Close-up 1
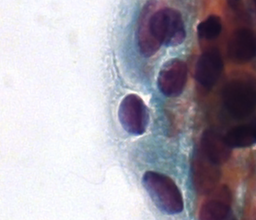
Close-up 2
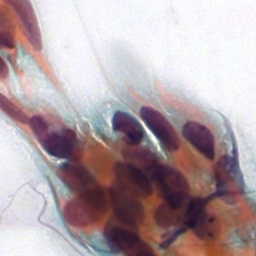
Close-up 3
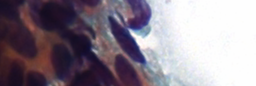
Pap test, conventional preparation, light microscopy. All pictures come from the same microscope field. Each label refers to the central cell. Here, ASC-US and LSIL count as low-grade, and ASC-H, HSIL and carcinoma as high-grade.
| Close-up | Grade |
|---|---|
| 1 | high-grade (ASC-H or worse) |
| 2 | high-grade (ASC-H or worse) |
| 3 | high-grade (ASC-H or worse) |